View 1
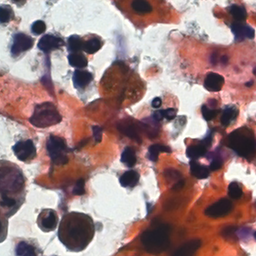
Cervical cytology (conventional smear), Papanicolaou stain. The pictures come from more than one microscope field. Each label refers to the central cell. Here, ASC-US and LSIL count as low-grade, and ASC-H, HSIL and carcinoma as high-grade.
Read as low-grade (ASC-US or LSIL).
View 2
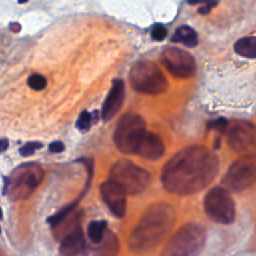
NILM.
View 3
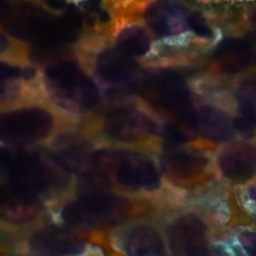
High-grade (ASC-H or worse).
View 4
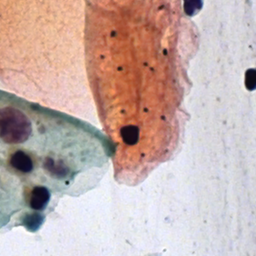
Read as NILM.
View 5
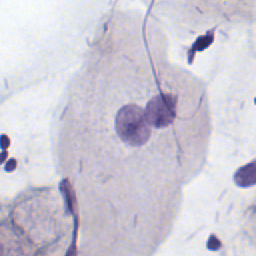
NILM.
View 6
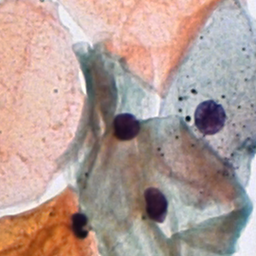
Classified as NILM.